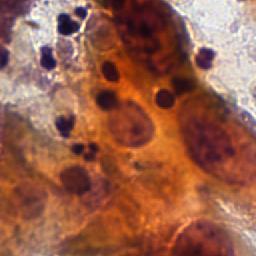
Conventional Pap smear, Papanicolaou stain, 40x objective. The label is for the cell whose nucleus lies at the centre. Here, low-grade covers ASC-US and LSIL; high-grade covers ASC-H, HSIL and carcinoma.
Read as negative for intraepithelial lesion or malignancy (NILM).